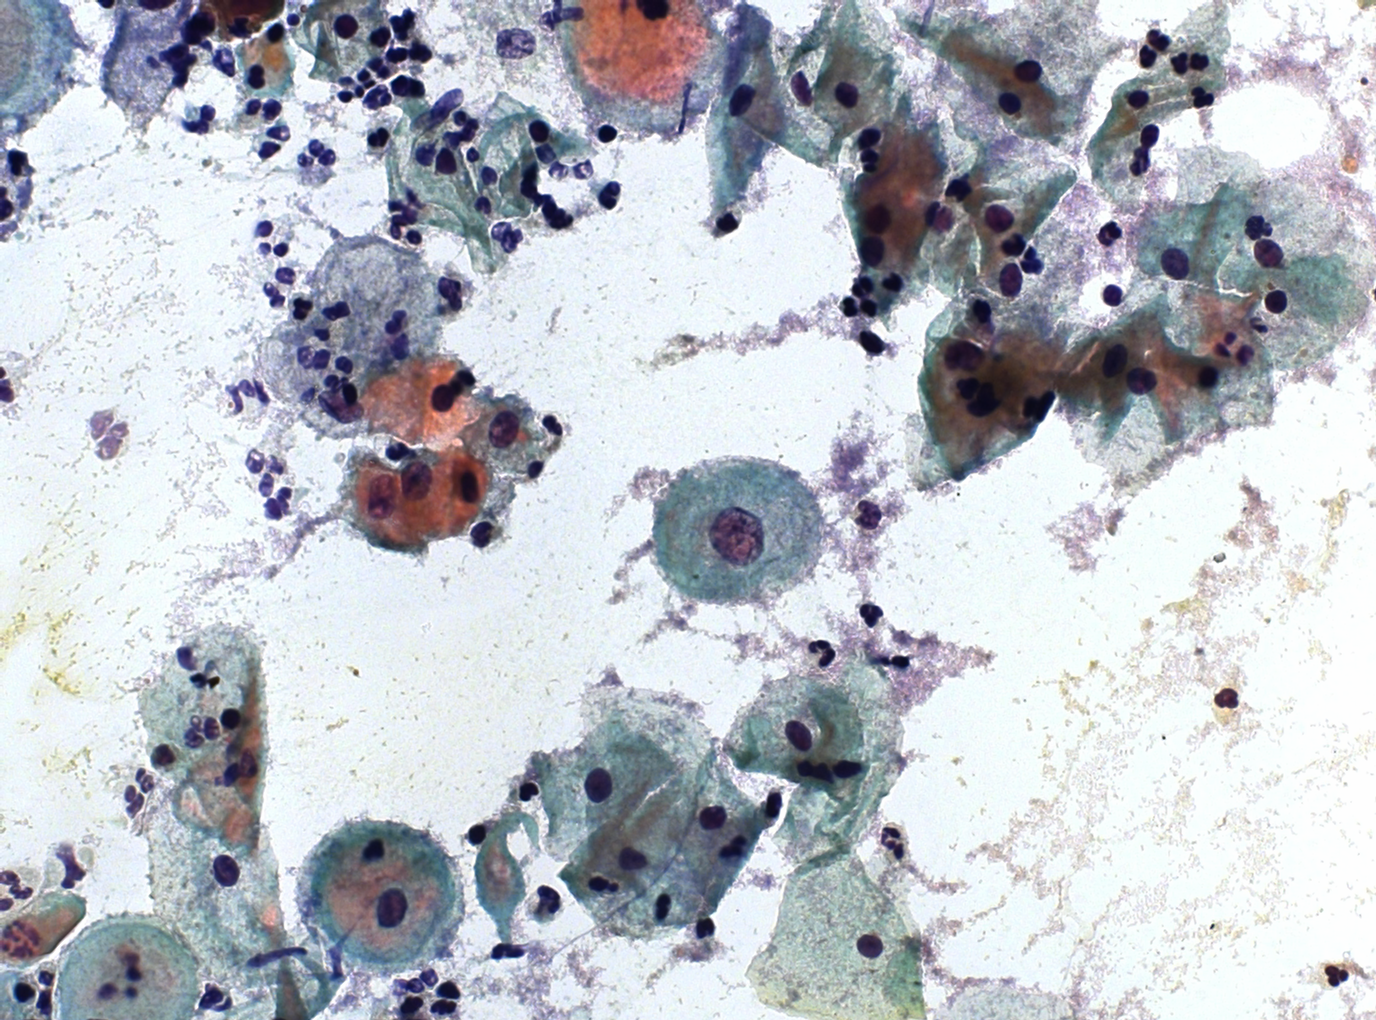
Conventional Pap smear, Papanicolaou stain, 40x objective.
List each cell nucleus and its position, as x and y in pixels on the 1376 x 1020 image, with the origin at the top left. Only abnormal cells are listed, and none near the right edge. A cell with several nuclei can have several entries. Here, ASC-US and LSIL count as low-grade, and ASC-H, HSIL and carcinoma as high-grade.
1. Atypical or low-grade squamous change (ASC-US or LSIL): x=736, y=532
Most severe finding listed: atypical or low-grade squamous change (ASC-US or LSIL).